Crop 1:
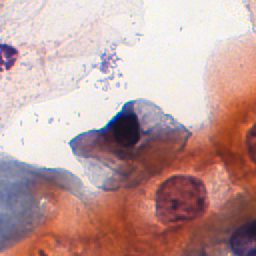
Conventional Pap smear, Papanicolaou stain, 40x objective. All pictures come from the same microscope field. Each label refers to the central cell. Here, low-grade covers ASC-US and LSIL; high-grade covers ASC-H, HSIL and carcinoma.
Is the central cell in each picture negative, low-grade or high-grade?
Seen here: low-grade (ASC-US or LSIL).
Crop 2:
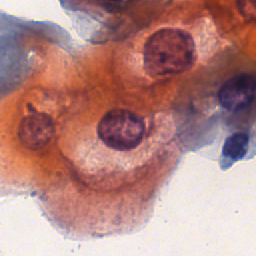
Interpretation: low-grade (ASC-US or LSIL).